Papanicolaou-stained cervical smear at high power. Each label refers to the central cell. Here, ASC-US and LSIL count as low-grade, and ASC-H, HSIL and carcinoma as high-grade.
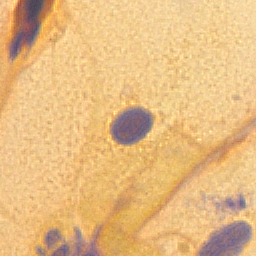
Seen here: negative for intraepithelial lesion or malignancy (NILM).